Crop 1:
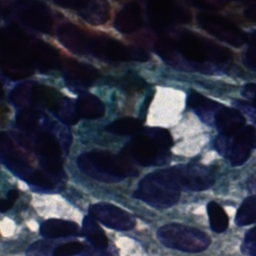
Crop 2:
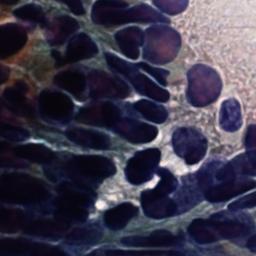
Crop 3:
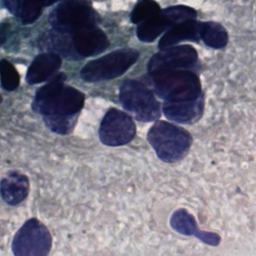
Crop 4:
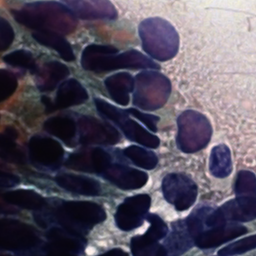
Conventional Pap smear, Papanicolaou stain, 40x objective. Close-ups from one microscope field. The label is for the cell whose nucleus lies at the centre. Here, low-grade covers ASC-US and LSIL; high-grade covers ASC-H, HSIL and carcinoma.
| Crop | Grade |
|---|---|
| 1 | high-grade |
| 2 | high-grade |
| 3 | high-grade |
| 4 | high-grade |